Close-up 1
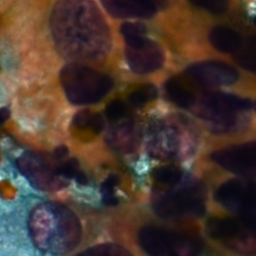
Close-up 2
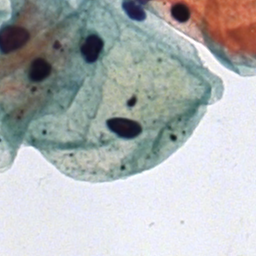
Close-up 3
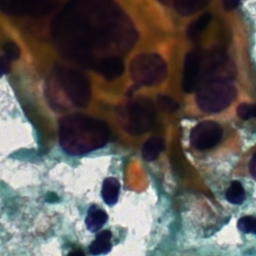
Cervical cytology (conventional smear), Papanicolaou stain.
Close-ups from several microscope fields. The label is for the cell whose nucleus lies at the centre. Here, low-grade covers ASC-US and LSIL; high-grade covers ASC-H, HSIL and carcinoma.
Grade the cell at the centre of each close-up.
Close-up 1: high-grade squamous abnormality (ASC-H, HSIL or carcinoma)
Close-up 2: negative for intraepithelial lesion or malignancy (NILM)
Close-up 3: high-grade squamous abnormality (ASC-H, HSIL or carcinoma)